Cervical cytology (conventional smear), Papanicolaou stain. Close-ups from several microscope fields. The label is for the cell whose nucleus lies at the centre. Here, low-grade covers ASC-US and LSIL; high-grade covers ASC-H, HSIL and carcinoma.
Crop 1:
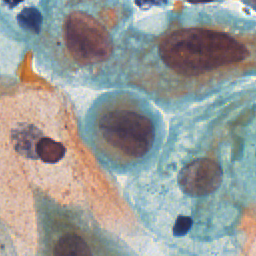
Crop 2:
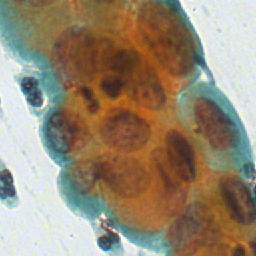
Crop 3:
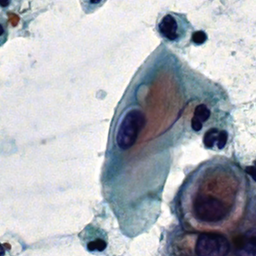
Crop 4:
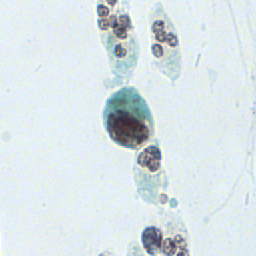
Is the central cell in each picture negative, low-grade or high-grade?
Crop 1: high-grade range, ASC-H to squamous cell carcinoma
Crop 2: negative for intraepithelial lesion or malignancy (NILM)
Crop 3: low-grade (ASC-US or LSIL)
Crop 4: high-grade range, ASC-H to squamous cell carcinoma